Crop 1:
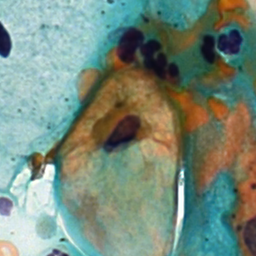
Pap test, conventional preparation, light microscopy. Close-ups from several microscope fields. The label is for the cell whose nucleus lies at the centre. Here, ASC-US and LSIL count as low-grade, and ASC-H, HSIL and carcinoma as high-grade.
Interpretation: NILM.
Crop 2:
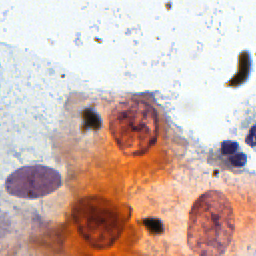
Classified as low-grade range, ASC-US to LSIL.
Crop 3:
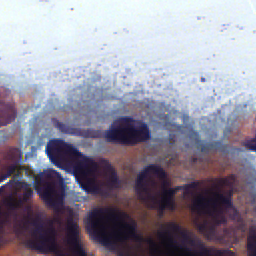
Seen here: high-grade.
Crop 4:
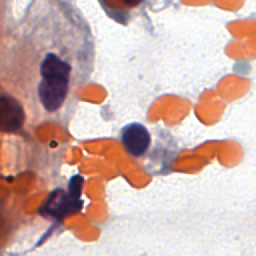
Interpretation: NILM.
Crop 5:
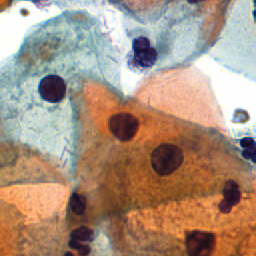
Seen here: NILM.
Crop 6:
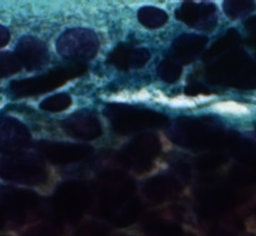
Classified as high-grade.